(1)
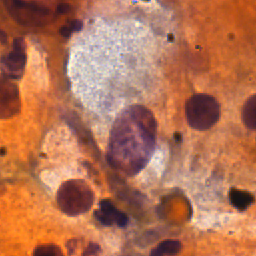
Pap test, conventional preparation, light microscopy.
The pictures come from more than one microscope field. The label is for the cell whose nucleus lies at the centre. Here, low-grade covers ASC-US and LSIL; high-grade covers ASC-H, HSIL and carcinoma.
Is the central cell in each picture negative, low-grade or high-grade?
Interpretation: low-grade.
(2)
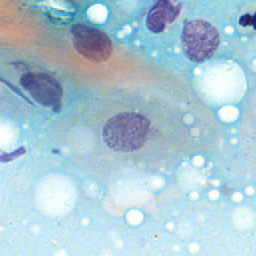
Interpretation: NILM.
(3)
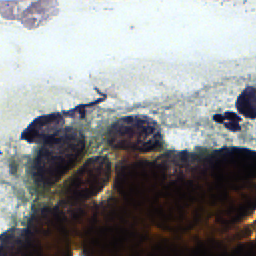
Classified as high-grade squamous abnormality (ASC-H, HSIL or carcinoma).
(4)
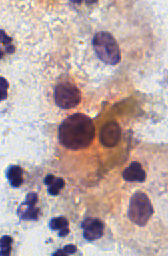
NILM.